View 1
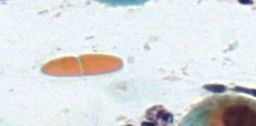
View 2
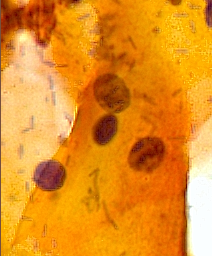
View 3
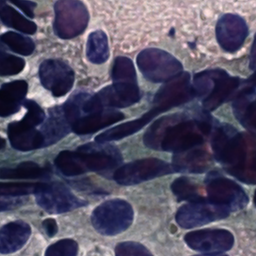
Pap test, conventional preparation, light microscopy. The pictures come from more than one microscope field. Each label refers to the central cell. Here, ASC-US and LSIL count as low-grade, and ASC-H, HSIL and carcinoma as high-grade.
View 1: NILM
View 2: NILM
View 3: high-grade range, ASC-H to squamous cell carcinoma